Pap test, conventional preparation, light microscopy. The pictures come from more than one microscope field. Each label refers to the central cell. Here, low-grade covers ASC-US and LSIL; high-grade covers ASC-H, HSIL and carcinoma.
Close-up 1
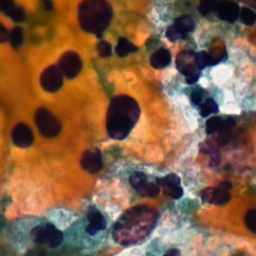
Interpretation: low-grade range, ASC-US to LSIL.
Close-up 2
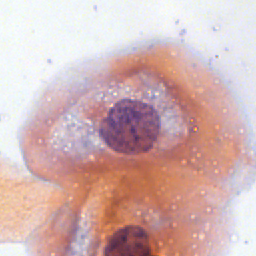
Interpretation: low-grade range, ASC-US to LSIL.
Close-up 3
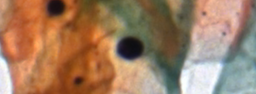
Interpretation: negative (NILM).
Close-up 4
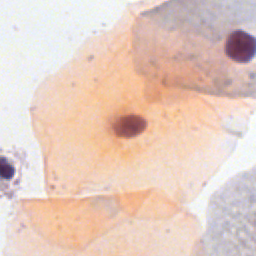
Interpretation: negative (NILM).
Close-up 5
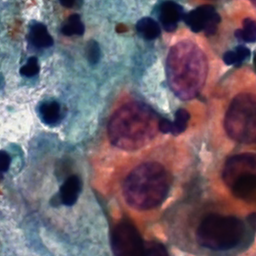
Seen here: high-grade squamous abnormality (ASC-H, HSIL or carcinoma).
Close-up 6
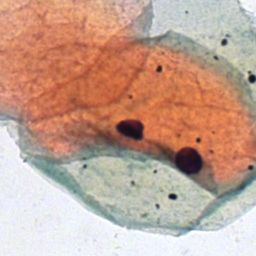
Interpretation: negative (NILM).